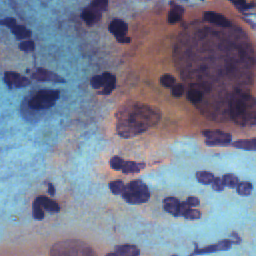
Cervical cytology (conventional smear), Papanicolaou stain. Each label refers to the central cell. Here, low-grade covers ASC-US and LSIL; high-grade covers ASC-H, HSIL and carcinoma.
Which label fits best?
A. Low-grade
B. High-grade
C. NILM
C. NILM